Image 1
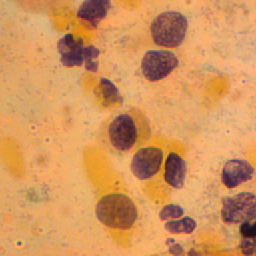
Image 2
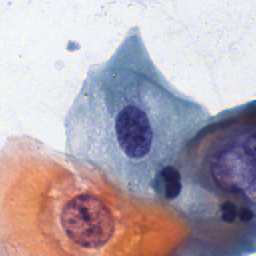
Cervical cytology (conventional smear), Papanicolaou stain.
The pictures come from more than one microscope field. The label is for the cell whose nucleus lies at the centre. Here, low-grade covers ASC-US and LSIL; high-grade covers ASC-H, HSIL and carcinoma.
Image 1: negative (NILM)
Image 2: low-grade range, ASC-US to LSIL